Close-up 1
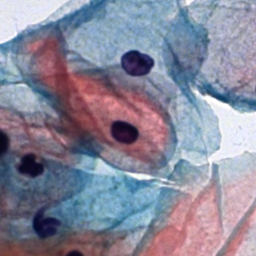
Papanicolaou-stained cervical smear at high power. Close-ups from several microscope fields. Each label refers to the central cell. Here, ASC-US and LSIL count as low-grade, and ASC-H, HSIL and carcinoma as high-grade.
{"grade": "NILM"}
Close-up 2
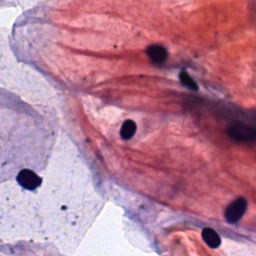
{"grade": "NILM"}
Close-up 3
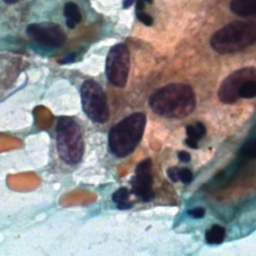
{"grade": "high-grade"}